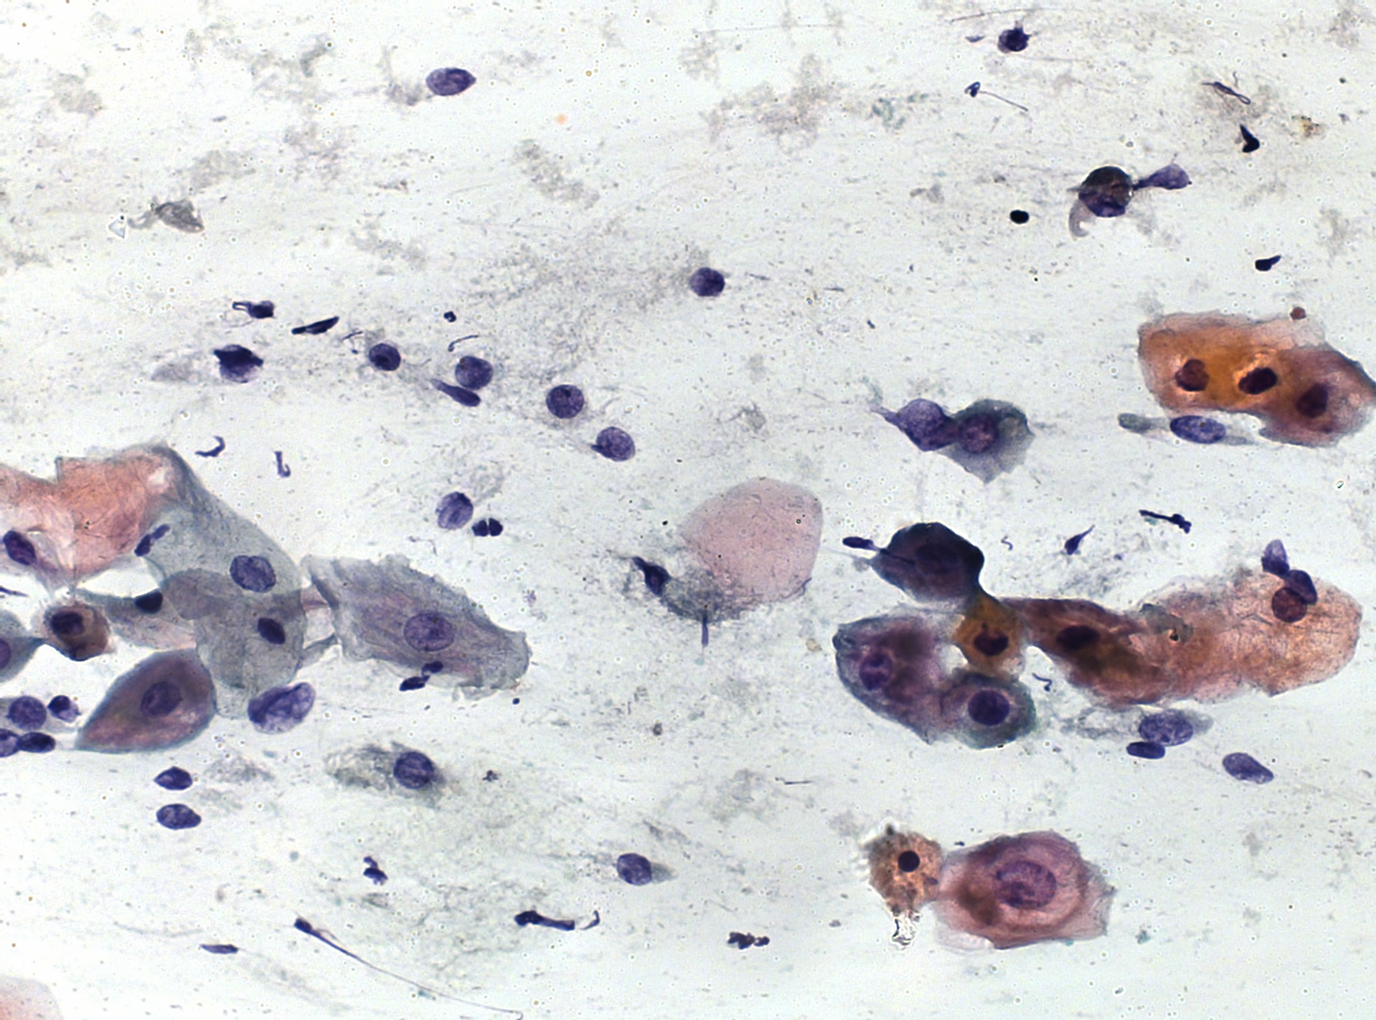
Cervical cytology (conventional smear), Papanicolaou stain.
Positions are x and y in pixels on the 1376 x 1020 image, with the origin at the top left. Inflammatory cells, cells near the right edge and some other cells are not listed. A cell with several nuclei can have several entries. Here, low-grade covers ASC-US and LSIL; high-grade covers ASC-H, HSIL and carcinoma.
Atypical or low-grade squamous change (ASC-US or LSIL): x=1188, y=371; x=1264, y=378; x=980, y=433; x=19, y=547; x=942, y=559; x=257, y=568; x=72, y=618; x=425, y=627; x=1082, y=635; x=992, y=637; x=882, y=667; x=157, y=697; x=988, y=703; x=1023, y=883
Negative for intraepithelial lesion or malignancy (NILM): x=153, y=595; x=272, y=631; x=903, y=857
Most severe finding listed: low-grade (ASC-US or LSIL).